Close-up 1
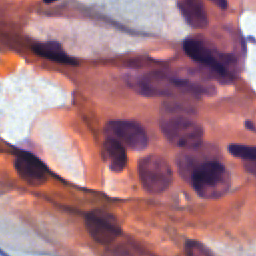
Cervical cytology (conventional smear), Papanicolaou stain.
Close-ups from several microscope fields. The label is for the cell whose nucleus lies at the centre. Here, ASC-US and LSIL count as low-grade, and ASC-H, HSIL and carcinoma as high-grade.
Read as negative for intraepithelial lesion or malignancy (NILM).
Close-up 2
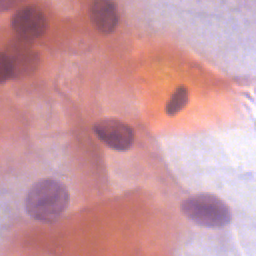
Read as negative for intraepithelial lesion or malignancy (NILM).
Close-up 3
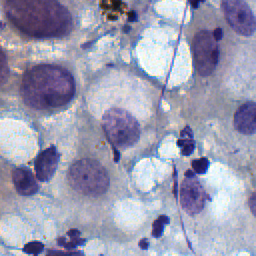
Read as negative for intraepithelial lesion or malignancy (NILM).
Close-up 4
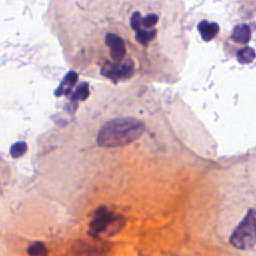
Interpretation: negative for intraepithelial lesion or malignancy (NILM).
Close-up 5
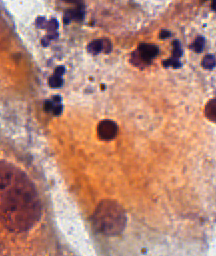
Read as negative for intraepithelial lesion or malignancy (NILM).
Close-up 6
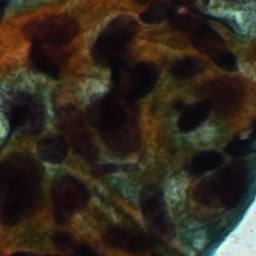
Classified as high-grade squamous abnormality (ASC-H, HSIL or carcinoma).